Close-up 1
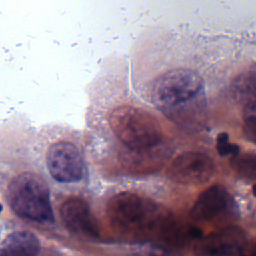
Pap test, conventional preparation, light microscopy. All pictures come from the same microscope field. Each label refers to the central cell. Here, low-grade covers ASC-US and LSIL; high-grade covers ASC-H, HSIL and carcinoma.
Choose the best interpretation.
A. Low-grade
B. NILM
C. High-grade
C. High-grade
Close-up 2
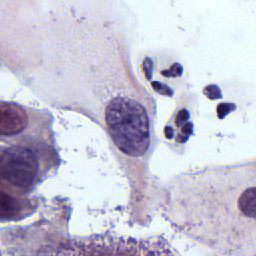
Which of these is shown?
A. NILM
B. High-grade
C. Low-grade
C. Low-grade